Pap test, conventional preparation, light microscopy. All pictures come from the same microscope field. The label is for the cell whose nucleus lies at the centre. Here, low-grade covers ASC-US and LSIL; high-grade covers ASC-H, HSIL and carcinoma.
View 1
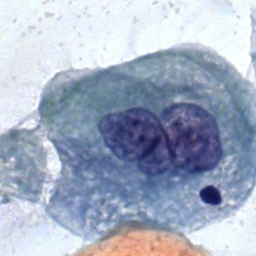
Interpretation: atypical or low-grade squamous change (ASC-US or LSIL).
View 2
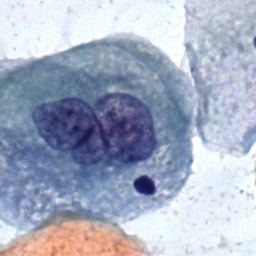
Read as atypical or low-grade squamous change (ASC-US or LSIL).
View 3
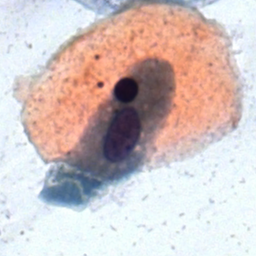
Read as negative (NILM).
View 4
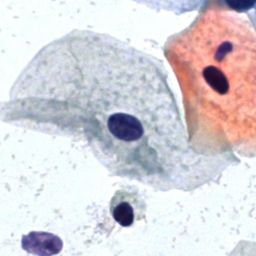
Read as negative (NILM).
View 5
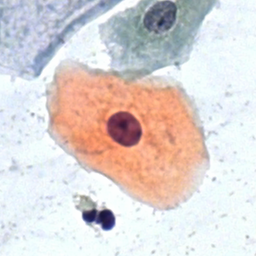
Read as negative (NILM).
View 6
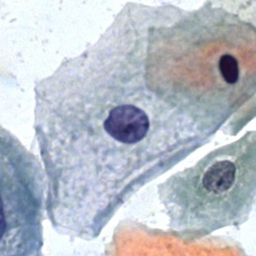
Interpretation: negative (NILM).
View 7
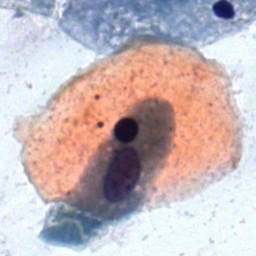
Interpretation: negative (NILM).
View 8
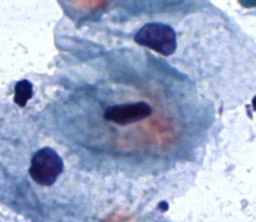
Negative (NILM).